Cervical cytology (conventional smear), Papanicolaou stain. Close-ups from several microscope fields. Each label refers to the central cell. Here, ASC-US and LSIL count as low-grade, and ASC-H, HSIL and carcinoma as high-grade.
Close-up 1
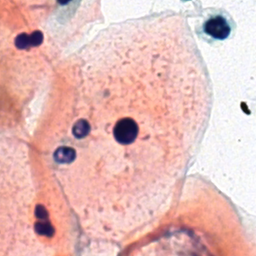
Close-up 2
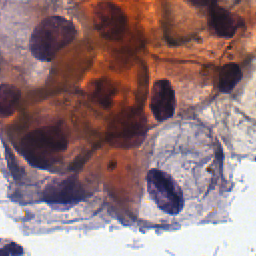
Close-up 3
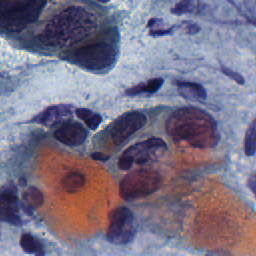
Close-up 1: NILM
Close-up 2: low-grade range, ASC-US to LSIL
Close-up 3: high-grade (ASC-H or worse)